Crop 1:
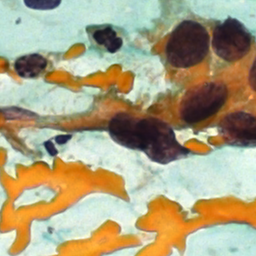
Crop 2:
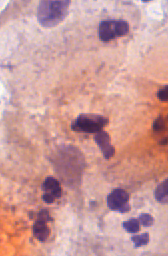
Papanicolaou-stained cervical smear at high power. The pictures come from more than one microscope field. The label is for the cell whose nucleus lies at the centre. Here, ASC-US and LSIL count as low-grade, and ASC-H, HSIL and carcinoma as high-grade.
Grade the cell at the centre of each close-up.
Crop 1: high-grade
Crop 2: negative (NILM)